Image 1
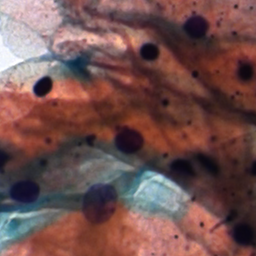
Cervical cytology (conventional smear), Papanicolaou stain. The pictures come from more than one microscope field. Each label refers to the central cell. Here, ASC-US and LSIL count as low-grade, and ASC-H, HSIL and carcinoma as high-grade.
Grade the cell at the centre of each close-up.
Seen here: NILM.
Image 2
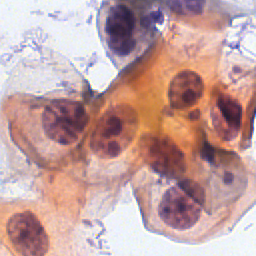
Read as low-grade.